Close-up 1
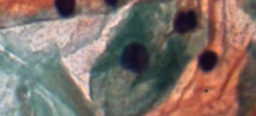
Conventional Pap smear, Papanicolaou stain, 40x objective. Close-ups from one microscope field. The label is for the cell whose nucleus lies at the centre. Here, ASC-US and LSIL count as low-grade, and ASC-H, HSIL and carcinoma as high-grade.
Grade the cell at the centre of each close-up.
Seen here: negative for intraepithelial lesion or malignancy (NILM).
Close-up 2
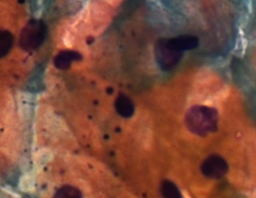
Interpretation: negative for intraepithelial lesion or malignancy (NILM).
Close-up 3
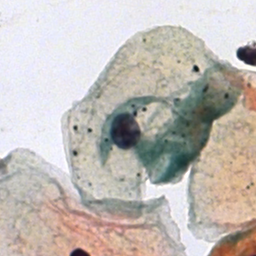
Interpretation: negative for intraepithelial lesion or malignancy (NILM).